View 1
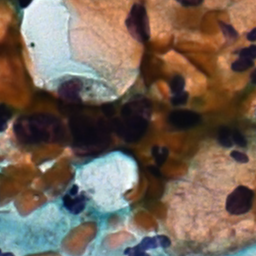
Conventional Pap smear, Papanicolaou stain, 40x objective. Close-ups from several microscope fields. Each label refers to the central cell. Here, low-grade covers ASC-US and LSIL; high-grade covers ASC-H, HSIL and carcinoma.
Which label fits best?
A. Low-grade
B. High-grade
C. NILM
B. High-grade
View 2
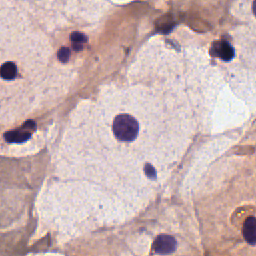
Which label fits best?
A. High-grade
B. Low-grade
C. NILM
C. NILM
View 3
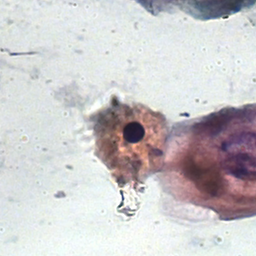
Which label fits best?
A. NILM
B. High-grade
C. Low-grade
A. NILM